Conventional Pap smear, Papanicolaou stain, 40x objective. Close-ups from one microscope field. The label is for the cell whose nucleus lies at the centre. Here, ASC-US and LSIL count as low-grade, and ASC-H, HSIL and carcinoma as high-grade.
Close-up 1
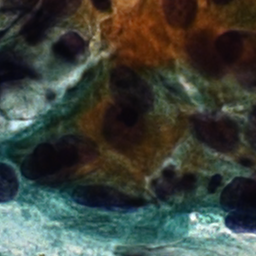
Interpretation: high-grade (ASC-H or worse).
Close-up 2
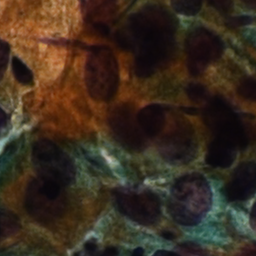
Classified as high-grade (ASC-H or worse).